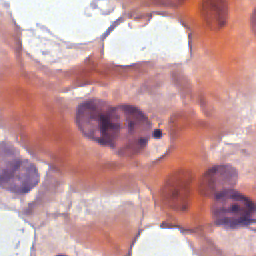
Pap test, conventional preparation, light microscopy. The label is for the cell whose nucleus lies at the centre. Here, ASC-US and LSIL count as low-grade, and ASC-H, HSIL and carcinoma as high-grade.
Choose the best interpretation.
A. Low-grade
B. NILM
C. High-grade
A. Low-grade